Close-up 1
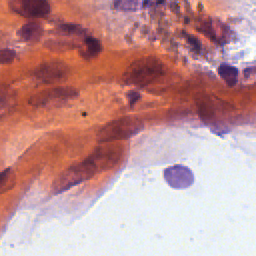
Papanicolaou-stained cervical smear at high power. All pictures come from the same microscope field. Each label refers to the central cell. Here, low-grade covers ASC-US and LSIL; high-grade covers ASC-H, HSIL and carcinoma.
Grade: low-grade range, ASC-US to LSIL
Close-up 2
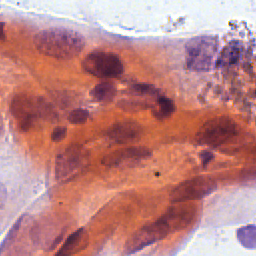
Grade: low-grade range, ASC-US to LSIL